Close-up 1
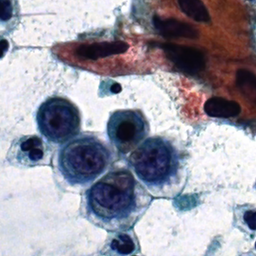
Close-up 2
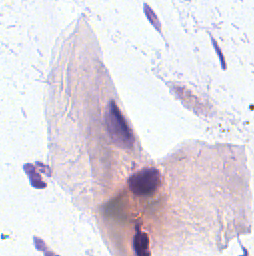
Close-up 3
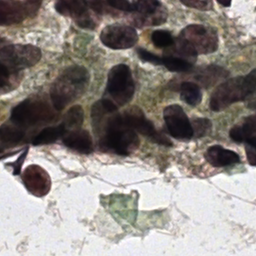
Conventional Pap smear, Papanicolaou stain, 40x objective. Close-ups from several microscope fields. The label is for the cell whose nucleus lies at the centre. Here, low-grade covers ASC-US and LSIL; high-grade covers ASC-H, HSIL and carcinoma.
Close-up 1: high-grade range, ASC-H to squamous cell carcinoma
Close-up 2: negative (NILM)
Close-up 3: high-grade range, ASC-H to squamous cell carcinoma